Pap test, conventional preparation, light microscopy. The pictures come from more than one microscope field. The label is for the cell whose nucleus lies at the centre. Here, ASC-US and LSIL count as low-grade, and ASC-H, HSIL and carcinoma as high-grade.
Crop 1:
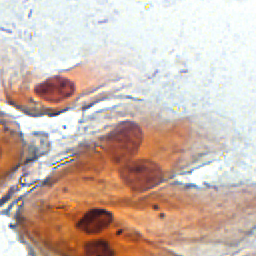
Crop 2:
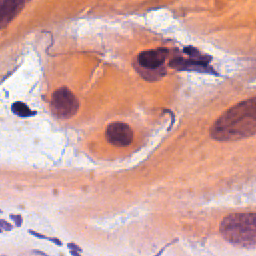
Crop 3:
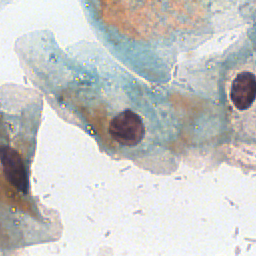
Crop 1: NILM
Crop 2: NILM
Crop 3: NILM